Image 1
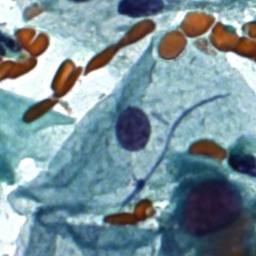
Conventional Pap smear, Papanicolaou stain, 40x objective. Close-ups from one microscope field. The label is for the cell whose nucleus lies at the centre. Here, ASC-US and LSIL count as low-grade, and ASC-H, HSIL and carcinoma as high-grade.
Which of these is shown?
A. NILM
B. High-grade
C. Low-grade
A. NILM
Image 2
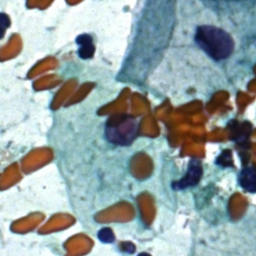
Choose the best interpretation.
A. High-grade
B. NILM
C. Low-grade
B. NILM
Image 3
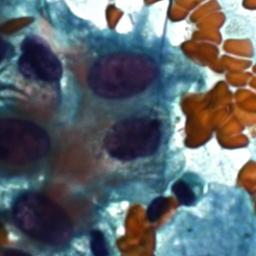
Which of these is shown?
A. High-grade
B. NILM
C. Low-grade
A. High-grade